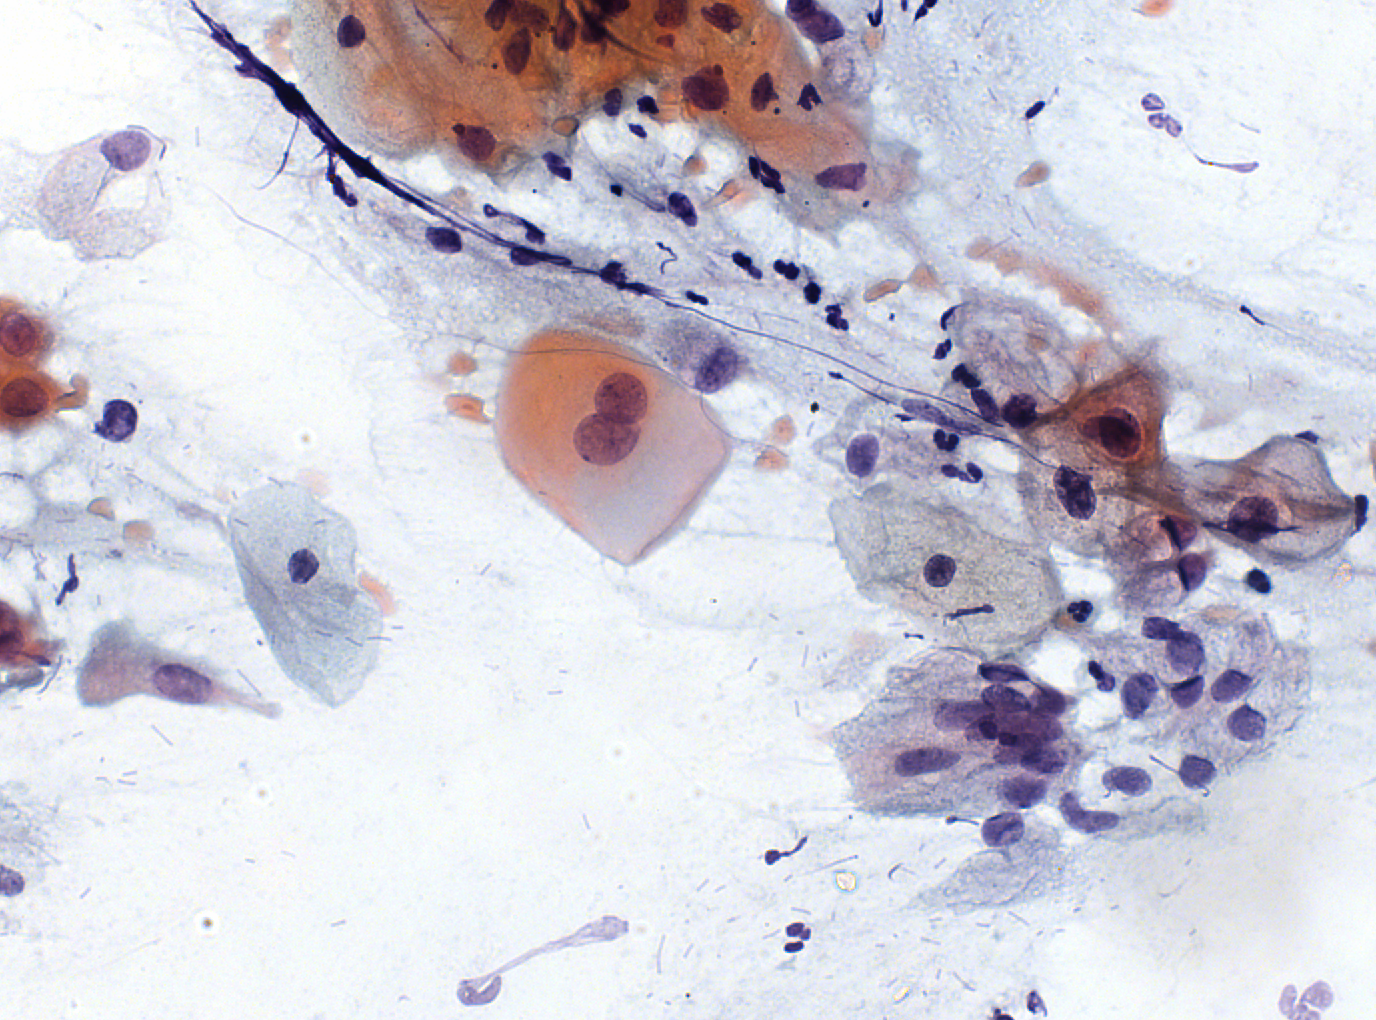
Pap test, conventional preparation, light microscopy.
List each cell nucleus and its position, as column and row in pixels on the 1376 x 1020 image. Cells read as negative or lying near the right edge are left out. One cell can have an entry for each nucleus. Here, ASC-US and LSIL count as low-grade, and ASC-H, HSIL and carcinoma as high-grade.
1. Low-grade range, ASC-US to LSIL: column 620, row 399
2. Low-grade range, ASC-US to LSIL: column 610, row 438
Most severe finding listed: low-grade range, ASC-US to LSIL.